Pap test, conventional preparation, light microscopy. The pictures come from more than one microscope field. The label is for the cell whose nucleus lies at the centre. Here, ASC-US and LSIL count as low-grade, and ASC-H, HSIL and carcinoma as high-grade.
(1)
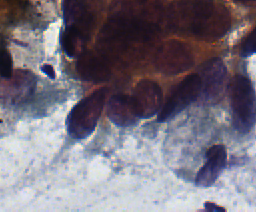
Grade: high-grade range, ASC-H to squamous cell carcinoma
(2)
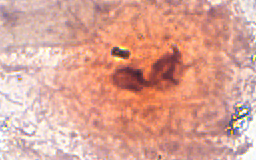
Grade: negative (NILM)
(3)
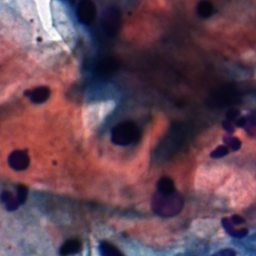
Grade: negative (NILM)
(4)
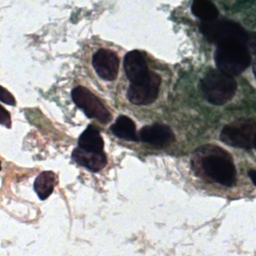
Grade: high-grade range, ASC-H to squamous cell carcinoma
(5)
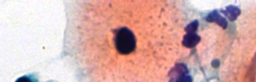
Grade: negative (NILM)